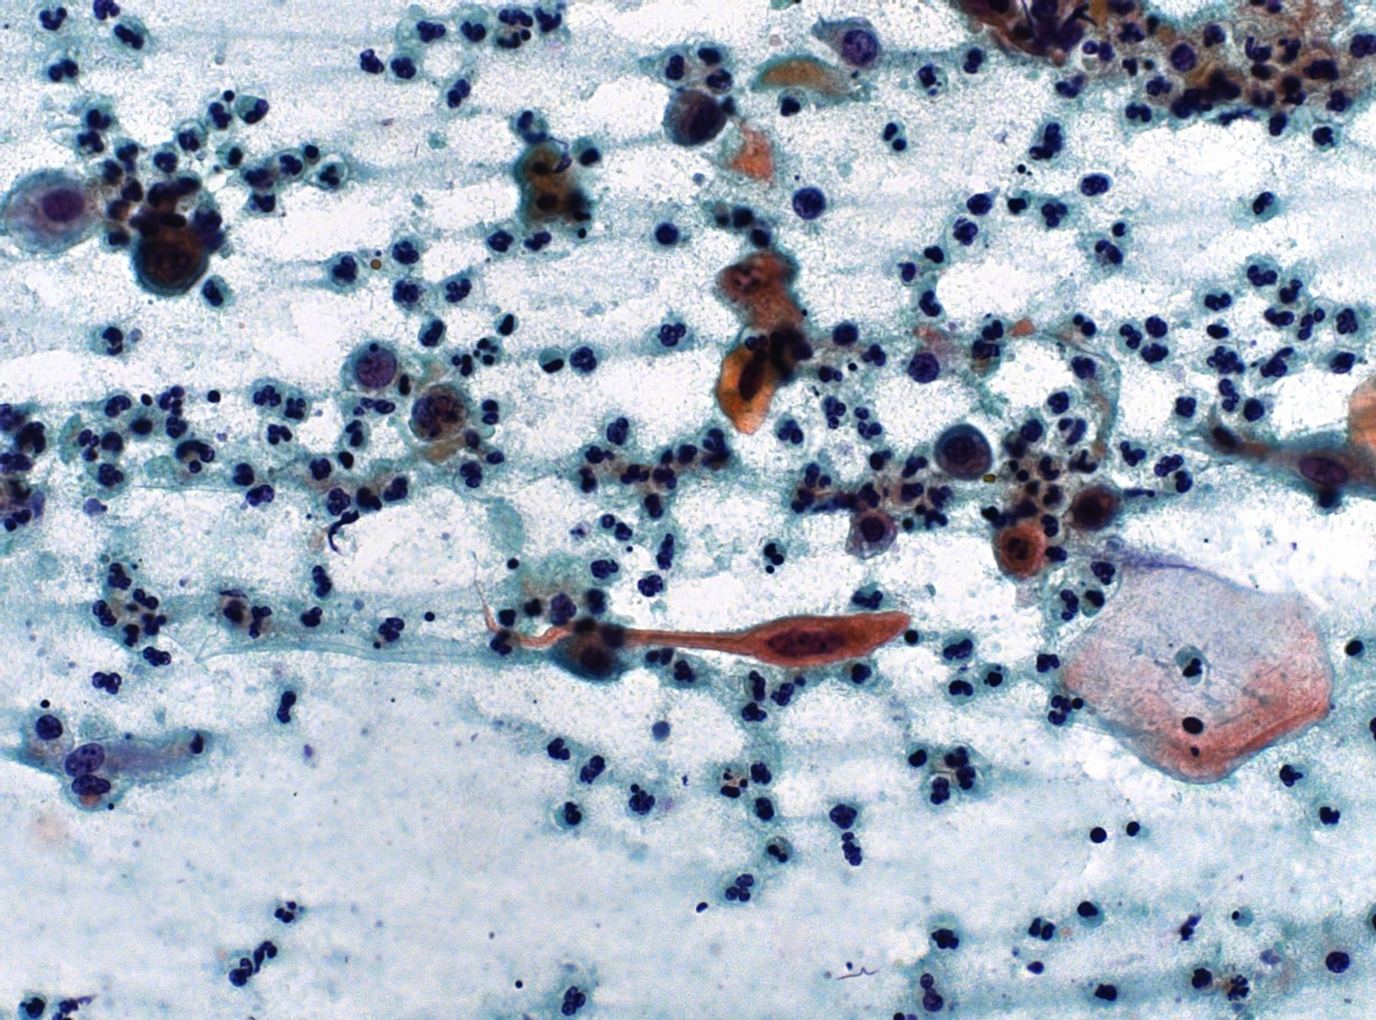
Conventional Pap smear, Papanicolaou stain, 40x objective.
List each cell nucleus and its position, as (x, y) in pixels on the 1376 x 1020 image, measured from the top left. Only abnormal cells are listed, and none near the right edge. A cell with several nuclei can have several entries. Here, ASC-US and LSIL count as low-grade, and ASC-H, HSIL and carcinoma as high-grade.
1. High-grade: (855, 45)
2. High-grade: (707, 118)
3. High-grade: (66, 202)
4. High-grade: (173, 264)
5. High-grade: (374, 370)
6. High-grade: (754, 379)
7. High-grade: (958, 447)
8. High-grade: (1095, 509)
9. High-grade: (807, 641)
Most severe finding listed: high-grade (ASC-H or worse).